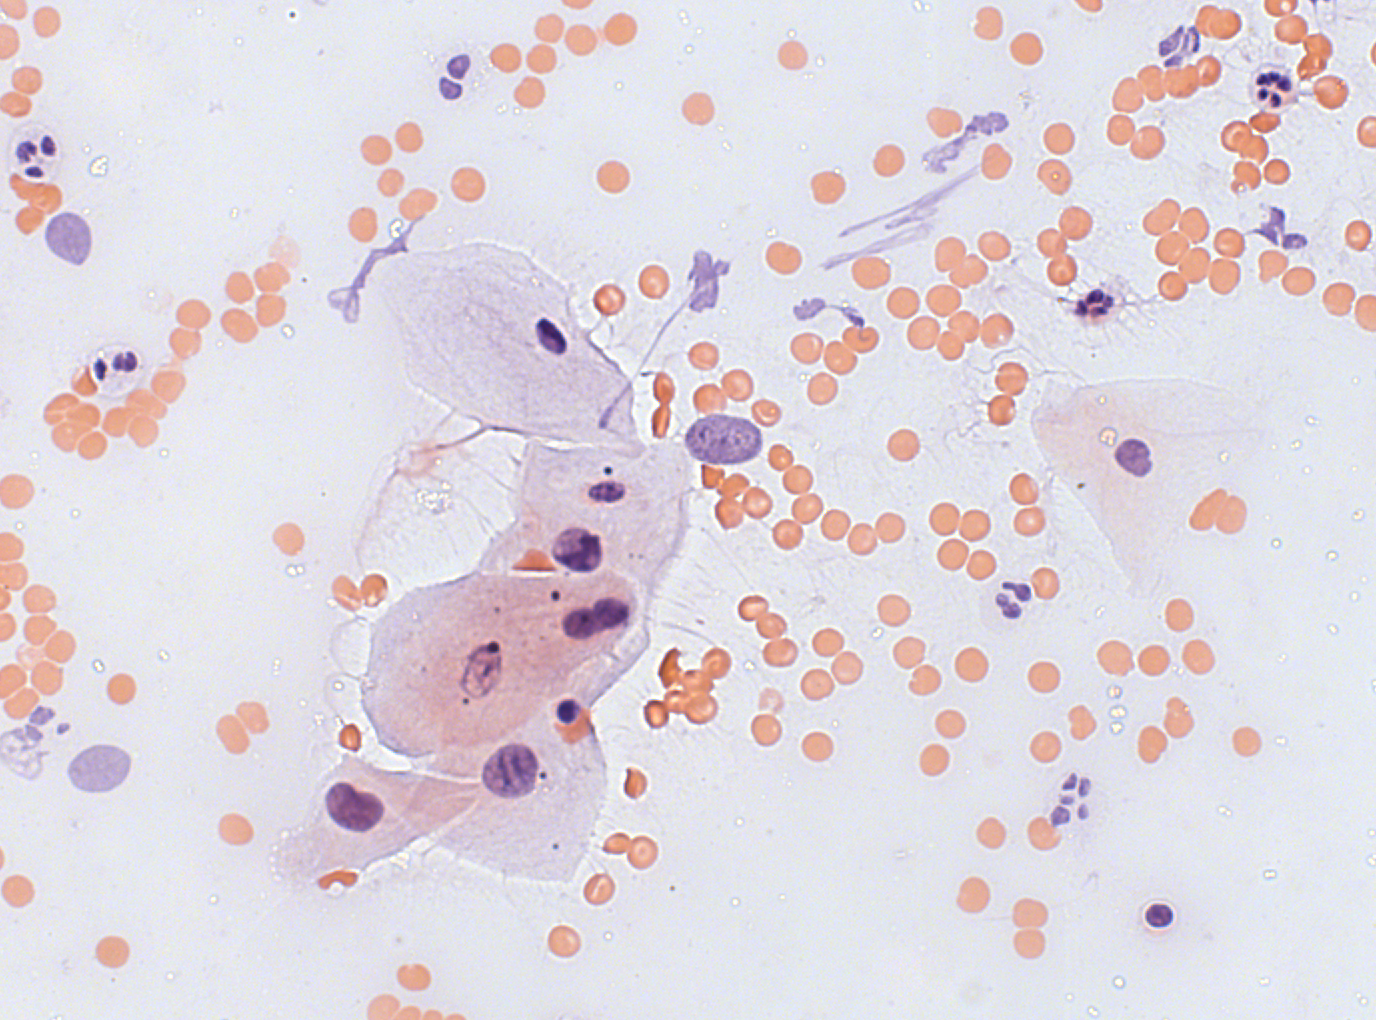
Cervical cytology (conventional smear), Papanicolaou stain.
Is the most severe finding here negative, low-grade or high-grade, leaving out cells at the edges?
Atypical or low-grade squamous change (ASC-US or LSIL).
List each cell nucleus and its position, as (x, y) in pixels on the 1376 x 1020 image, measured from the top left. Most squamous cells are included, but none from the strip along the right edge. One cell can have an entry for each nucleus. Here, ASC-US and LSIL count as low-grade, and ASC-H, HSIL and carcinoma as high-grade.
Atypical or low-grade squamous change (ASC-US or LSIL): (583, 541); (489, 661); (512, 774); (347, 806)
Negative (NILM): (548, 333); (1134, 451); (603, 491); (603, 611); (588, 620)
Listed nuclei by grade: 5 NILM and 4 low-grade.